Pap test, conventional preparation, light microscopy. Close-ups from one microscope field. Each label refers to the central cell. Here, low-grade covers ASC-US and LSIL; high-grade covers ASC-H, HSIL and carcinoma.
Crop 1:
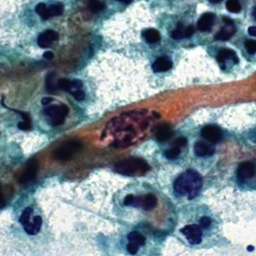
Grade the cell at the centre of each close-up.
Seen here: high-grade squamous abnormality (ASC-H, HSIL or carcinoma).
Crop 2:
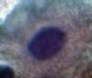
Classified as low-grade (ASC-US or LSIL).
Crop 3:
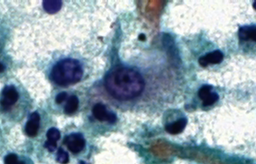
Read as high-grade squamous abnormality (ASC-H, HSIL or carcinoma).